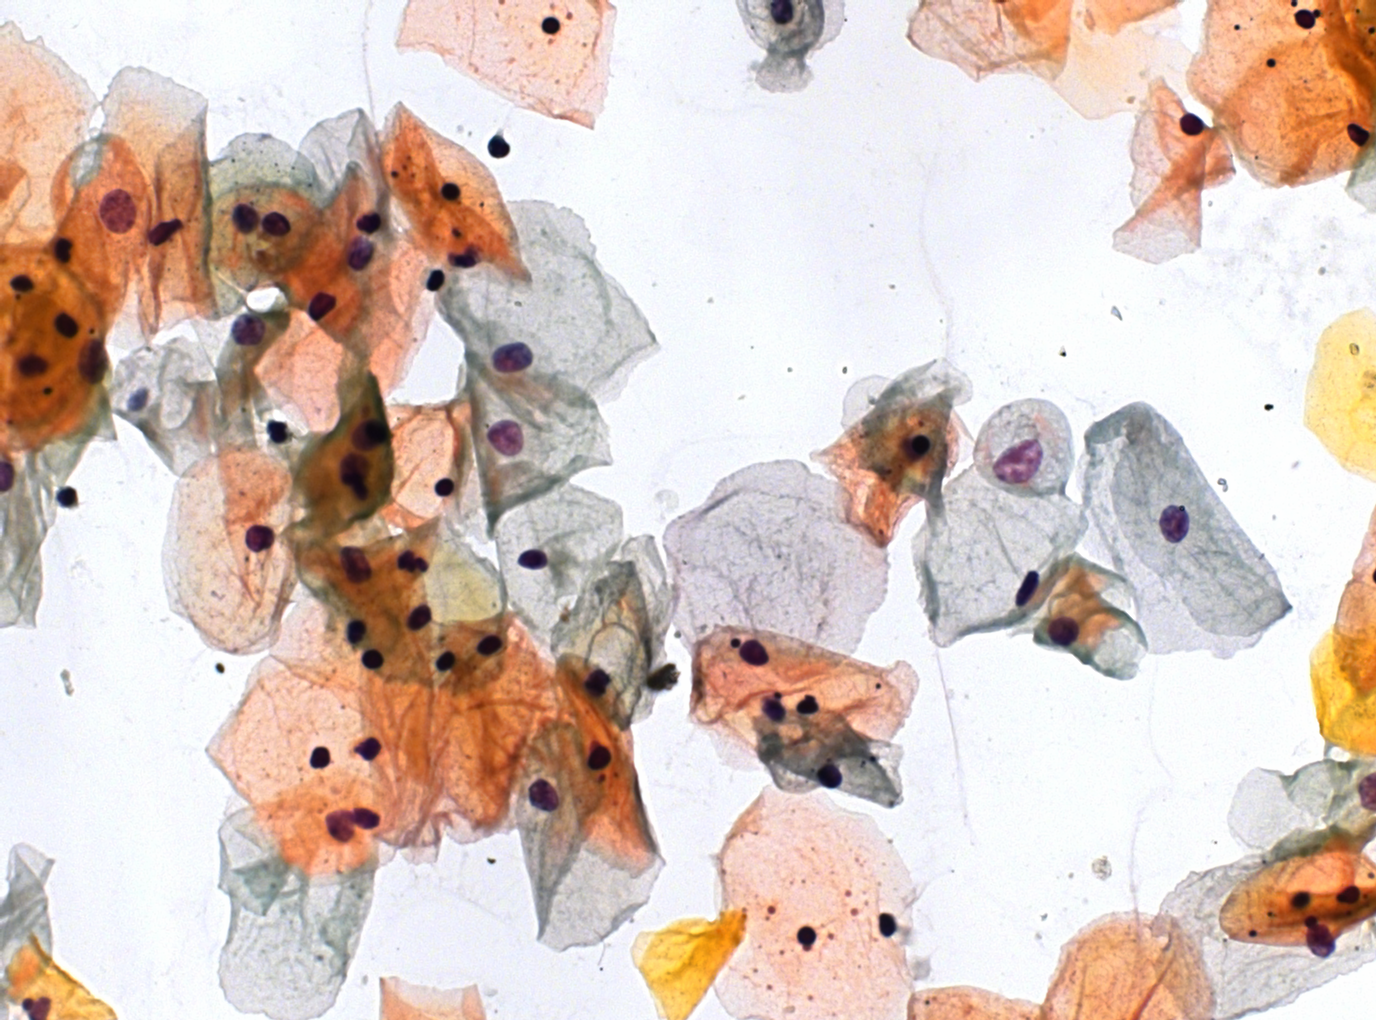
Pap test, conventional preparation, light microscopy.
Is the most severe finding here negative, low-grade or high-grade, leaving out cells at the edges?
Low-grade range, ASC-US to LSIL.
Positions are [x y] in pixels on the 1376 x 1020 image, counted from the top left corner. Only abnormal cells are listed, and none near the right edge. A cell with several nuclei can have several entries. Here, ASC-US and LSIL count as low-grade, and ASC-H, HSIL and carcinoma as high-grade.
1. Low-grade (ASC-US or LSIL): [119 208]
2. Low-grade (ASC-US or LSIL): [1020 460]